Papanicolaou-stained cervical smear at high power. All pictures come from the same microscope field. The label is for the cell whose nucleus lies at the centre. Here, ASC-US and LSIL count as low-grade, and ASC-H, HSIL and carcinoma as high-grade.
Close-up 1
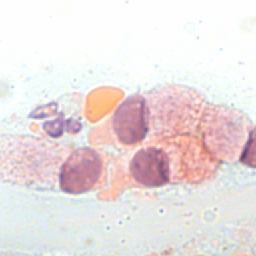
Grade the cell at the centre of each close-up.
Read as negative (NILM).
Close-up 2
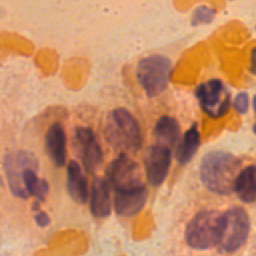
Seen here: negative (NILM).
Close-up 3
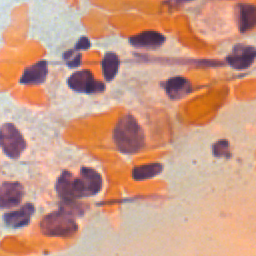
Classified as negative (NILM).
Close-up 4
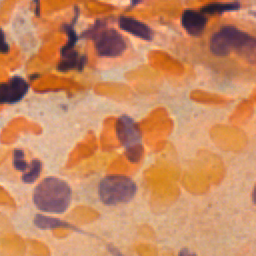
Interpretation: negative (NILM).
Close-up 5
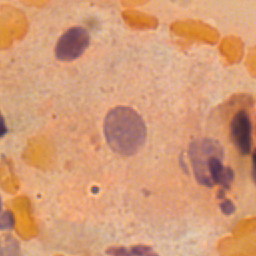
Interpretation: negative (NILM).